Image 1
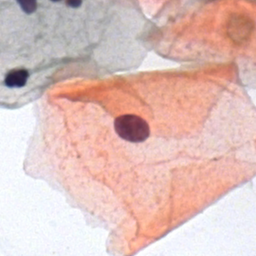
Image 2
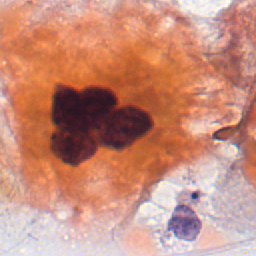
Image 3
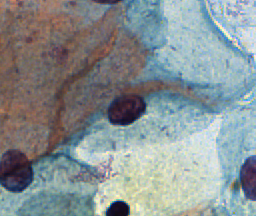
Papanicolaou-stained cervical smear at high power.
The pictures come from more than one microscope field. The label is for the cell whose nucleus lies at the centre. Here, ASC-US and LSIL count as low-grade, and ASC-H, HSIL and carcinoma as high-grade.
Image 1: negative for intraepithelial lesion or malignancy (NILM)
Image 2: low-grade
Image 3: negative for intraepithelial lesion or malignancy (NILM)